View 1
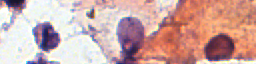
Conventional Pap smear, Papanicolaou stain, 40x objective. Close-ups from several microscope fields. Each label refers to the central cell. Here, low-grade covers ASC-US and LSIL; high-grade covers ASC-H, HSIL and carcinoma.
Negative (NILM).
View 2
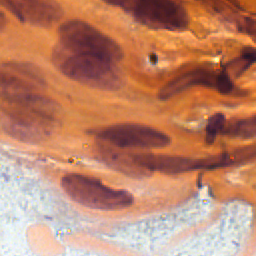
Seen here: low-grade (ASC-US or LSIL).
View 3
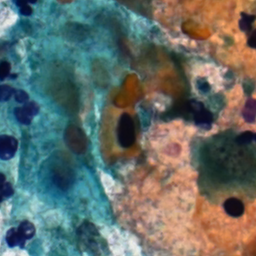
Classified as negative (NILM).
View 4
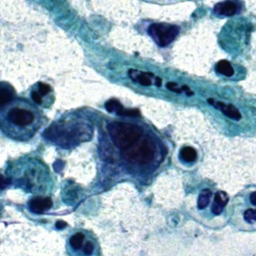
Classified as high-grade range, ASC-H to squamous cell carcinoma.
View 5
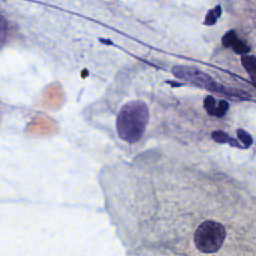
Interpretation: negative (NILM).